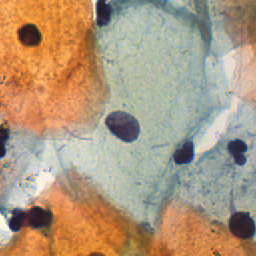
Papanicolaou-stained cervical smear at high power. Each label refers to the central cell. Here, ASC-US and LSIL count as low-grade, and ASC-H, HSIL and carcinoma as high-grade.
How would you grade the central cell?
Classified as negative for intraepithelial lesion or malignancy (NILM).